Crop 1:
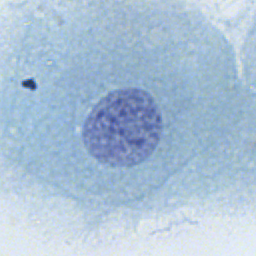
Papanicolaou-stained cervical smear at high power.
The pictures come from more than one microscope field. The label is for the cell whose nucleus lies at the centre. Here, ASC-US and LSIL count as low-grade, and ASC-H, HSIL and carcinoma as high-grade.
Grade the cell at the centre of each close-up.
Read as low-grade.
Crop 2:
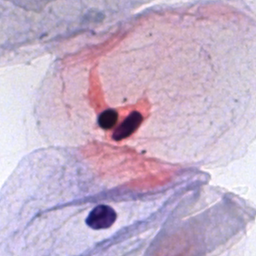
Seen here: NILM.
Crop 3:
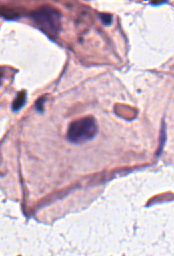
Read as NILM.
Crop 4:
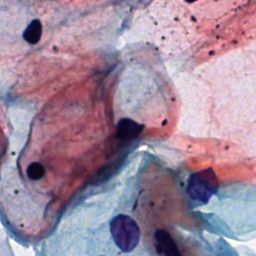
Interpretation: NILM.